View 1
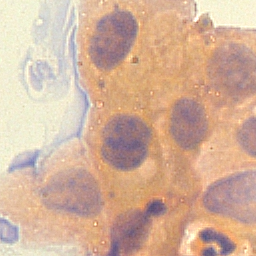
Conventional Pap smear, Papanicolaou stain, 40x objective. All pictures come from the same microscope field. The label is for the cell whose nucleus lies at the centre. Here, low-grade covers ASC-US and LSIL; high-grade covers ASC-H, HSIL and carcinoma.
{"grade": "low-grade"}
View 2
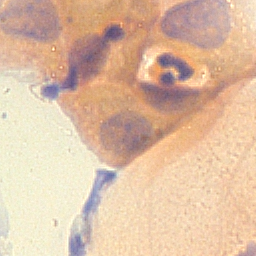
{"grade": "low-grade"}
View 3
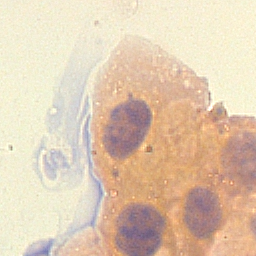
{"grade": "low-grade"}
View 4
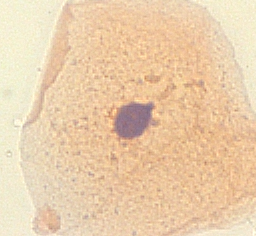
{"grade": "NILM"}